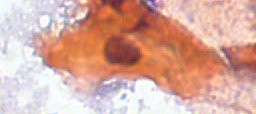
Conventional Pap smear, Papanicolaou stain, 40x objective.
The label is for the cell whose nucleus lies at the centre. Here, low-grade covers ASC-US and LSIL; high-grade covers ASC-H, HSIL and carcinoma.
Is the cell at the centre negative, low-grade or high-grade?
Classified as NILM.